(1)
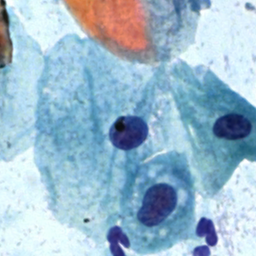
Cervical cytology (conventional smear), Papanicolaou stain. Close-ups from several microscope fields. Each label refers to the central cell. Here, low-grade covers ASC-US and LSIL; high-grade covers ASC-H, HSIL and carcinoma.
Negative (NILM).
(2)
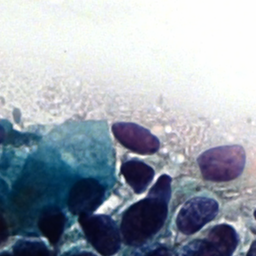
Interpretation: high-grade.
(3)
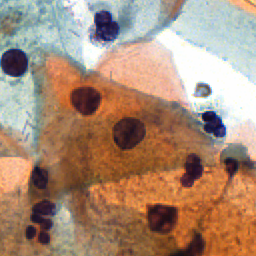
Seen here: negative (NILM).
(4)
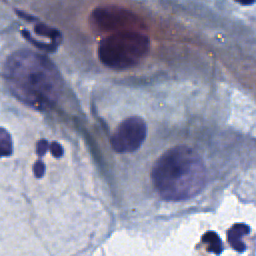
Seen here: negative (NILM).
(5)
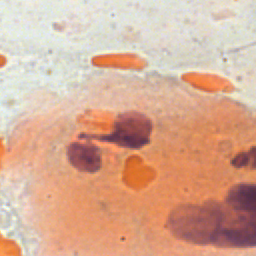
Read as negative (NILM).